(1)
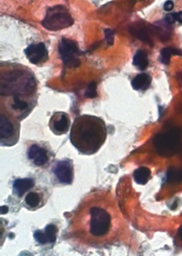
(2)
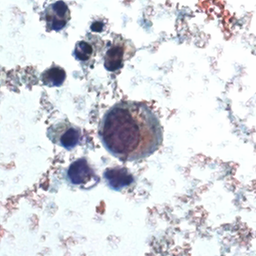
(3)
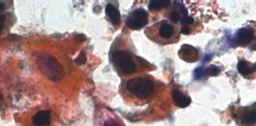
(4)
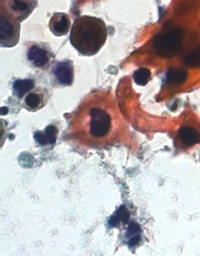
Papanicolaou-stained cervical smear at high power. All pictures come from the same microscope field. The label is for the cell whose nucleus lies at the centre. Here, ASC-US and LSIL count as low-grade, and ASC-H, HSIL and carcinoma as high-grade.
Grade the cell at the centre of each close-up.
Image 1: high-grade squamous abnormality (ASC-H, HSIL or carcinoma)
Image 2: negative (NILM)
Image 3: high-grade squamous abnormality (ASC-H, HSIL or carcinoma)
Image 4: low-grade